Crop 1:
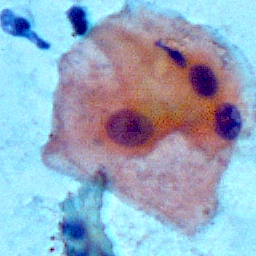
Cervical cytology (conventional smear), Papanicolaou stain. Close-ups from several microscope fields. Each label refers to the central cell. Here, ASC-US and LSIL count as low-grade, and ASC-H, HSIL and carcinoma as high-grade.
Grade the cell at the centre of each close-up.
Read as NILM.
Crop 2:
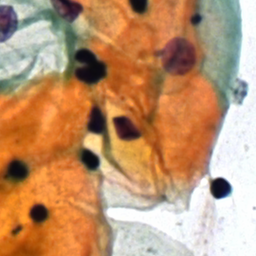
Read as NILM.
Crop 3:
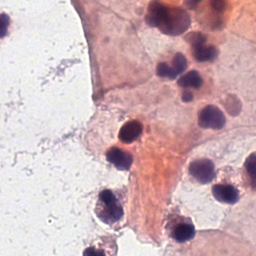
Classified as NILM.
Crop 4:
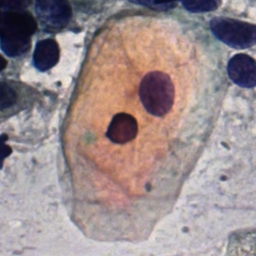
NILM.
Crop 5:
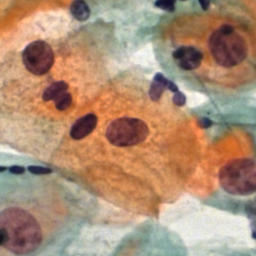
Interpretation: NILM.
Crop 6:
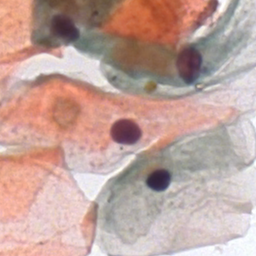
Classified as NILM.